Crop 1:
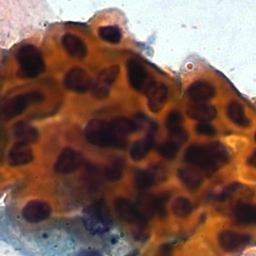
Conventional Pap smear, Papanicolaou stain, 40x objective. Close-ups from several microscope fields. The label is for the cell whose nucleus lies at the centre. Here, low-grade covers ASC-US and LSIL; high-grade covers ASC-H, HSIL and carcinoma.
Seen here: low-grade range, ASC-US to LSIL.
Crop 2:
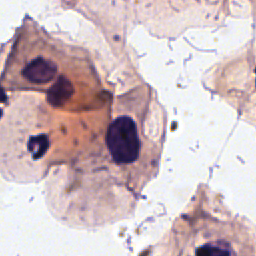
Low-grade range, ASC-US to LSIL.
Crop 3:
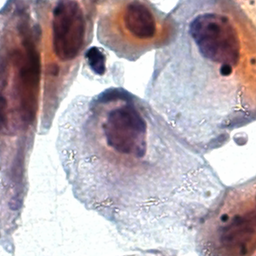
Low-grade range, ASC-US to LSIL.
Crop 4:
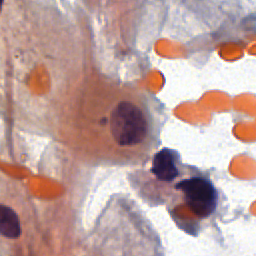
Seen here: negative for intraepithelial lesion or malignancy (NILM).
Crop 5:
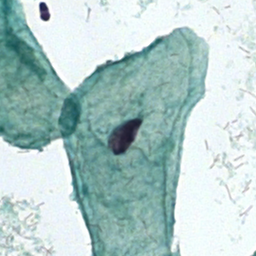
Classified as negative for intraepithelial lesion or malignancy (NILM).
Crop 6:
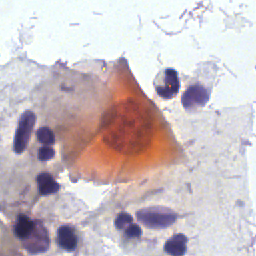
Interpretation: low-grade range, ASC-US to LSIL.